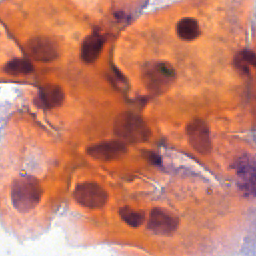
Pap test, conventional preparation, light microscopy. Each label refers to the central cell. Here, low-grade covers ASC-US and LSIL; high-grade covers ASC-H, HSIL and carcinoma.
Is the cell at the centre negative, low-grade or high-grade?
Classified as negative (NILM).